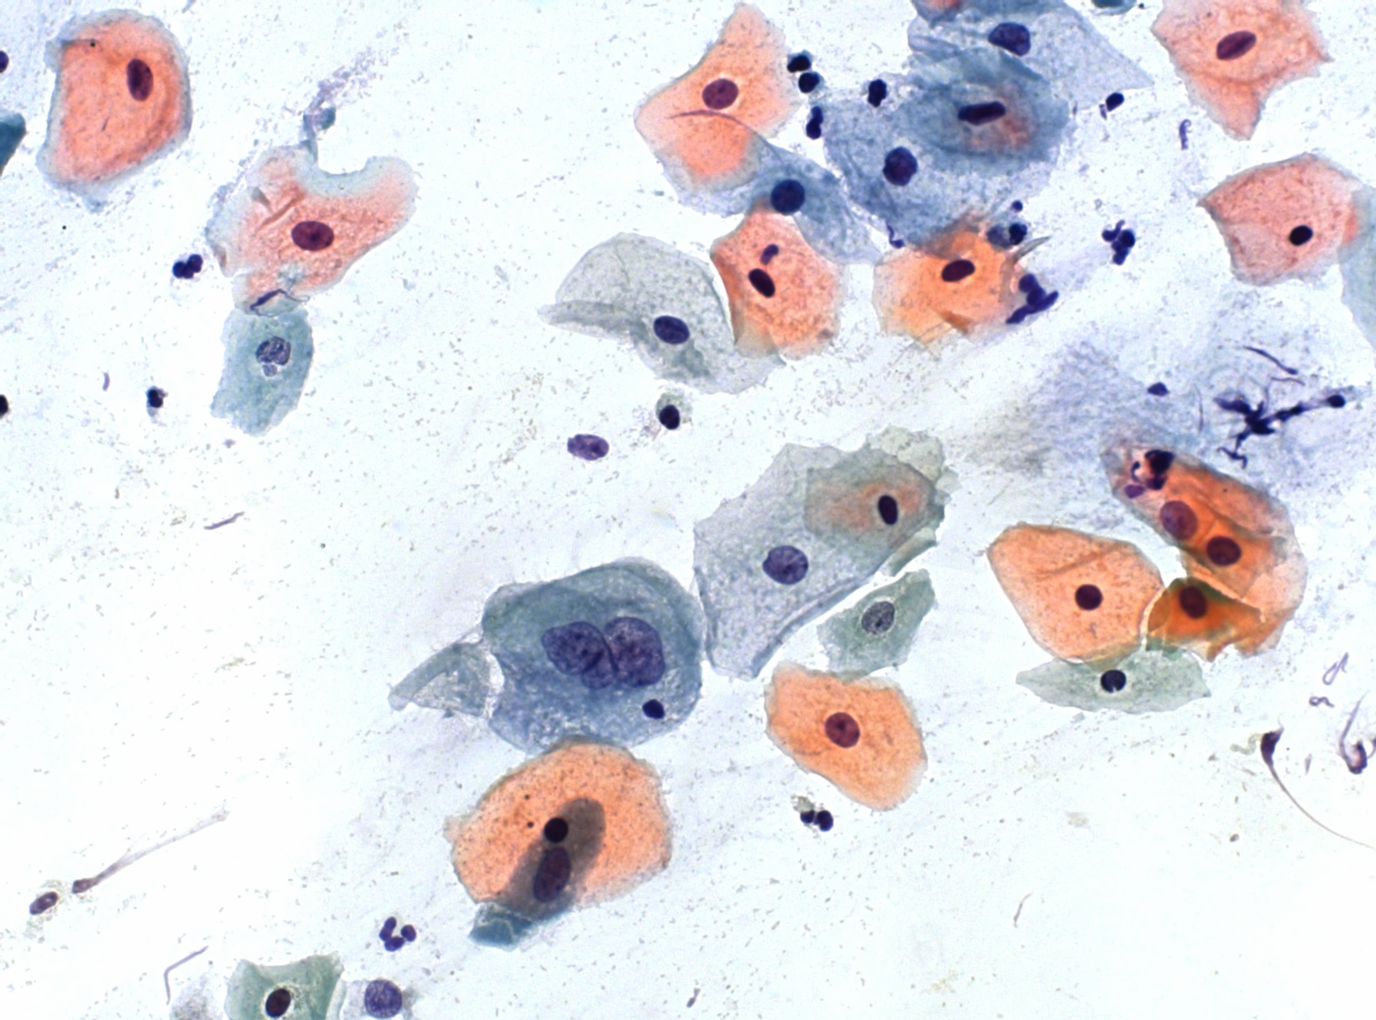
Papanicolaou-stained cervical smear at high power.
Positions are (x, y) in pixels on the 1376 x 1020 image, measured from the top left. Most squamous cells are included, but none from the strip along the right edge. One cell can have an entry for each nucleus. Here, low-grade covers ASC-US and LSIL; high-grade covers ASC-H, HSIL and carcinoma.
Atypical or low-grade squamous change (ASC-US or LSIL): (571, 642); (637, 652)
Negative (NILM): (1011, 40); (1234, 44); (142, 74); (724, 94); (982, 111); (902, 164); (787, 191); (314, 238); (956, 268); (766, 279); (674, 331); (886, 511); (1183, 522); (1227, 547); (787, 569); (1087, 593); (1192, 597); (872, 614); (1115, 679); (846, 729); (558, 828); (558, 868); (279, 1002)
Most severe finding listed: low-grade (ASC-US or LSIL).